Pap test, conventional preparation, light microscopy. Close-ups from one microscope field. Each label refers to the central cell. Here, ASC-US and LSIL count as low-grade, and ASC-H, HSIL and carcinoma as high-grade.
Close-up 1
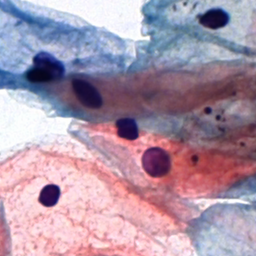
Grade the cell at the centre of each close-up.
Classified as negative for intraepithelial lesion or malignancy (NILM).
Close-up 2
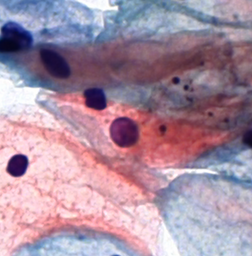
Read as negative for intraepithelial lesion or malignancy (NILM).
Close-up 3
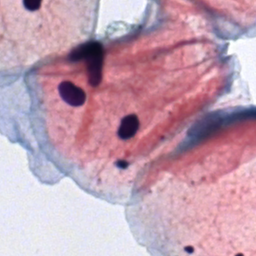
Read as negative for intraepithelial lesion or malignancy (NILM).
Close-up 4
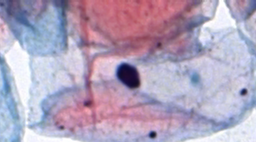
Negative for intraepithelial lesion or malignancy (NILM).
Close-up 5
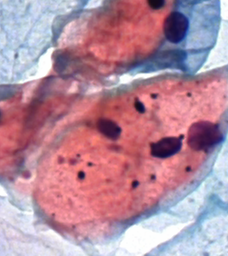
Read as negative for intraepithelial lesion or malignancy (NILM).